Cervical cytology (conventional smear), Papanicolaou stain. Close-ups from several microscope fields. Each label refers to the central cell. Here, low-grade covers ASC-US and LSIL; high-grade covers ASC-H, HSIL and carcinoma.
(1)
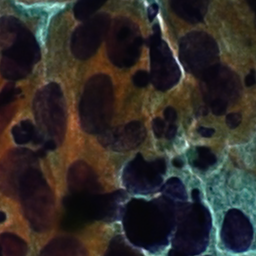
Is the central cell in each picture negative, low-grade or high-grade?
Seen here: high-grade.
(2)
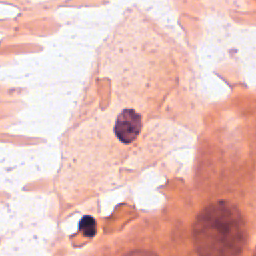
Seen here: NILM.
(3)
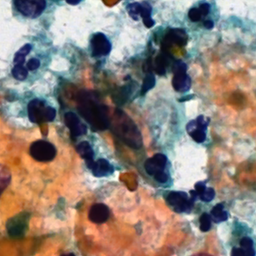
High-grade.
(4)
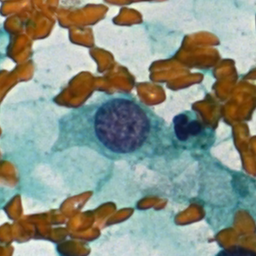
Read as high-grade.
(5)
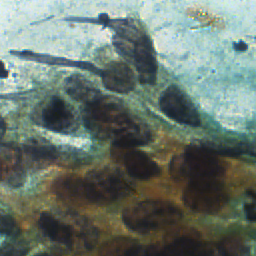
Seen here: high-grade.
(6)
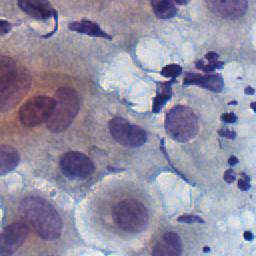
Seen here: NILM.
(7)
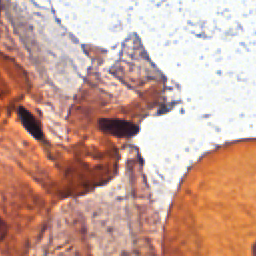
NILM.
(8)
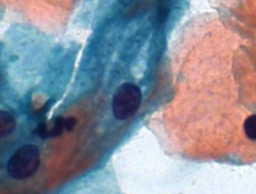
Read as NILM.